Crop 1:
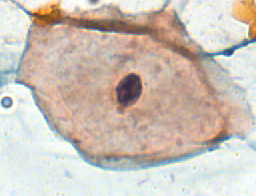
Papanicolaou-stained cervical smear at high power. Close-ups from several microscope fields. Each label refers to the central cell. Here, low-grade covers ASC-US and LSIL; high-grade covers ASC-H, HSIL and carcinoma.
Interpretation: negative (NILM).
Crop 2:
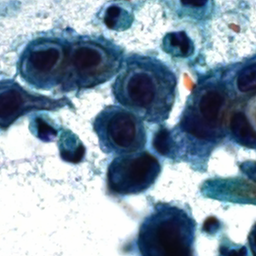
Interpretation: high-grade squamous abnormality (ASC-H, HSIL or carcinoma).
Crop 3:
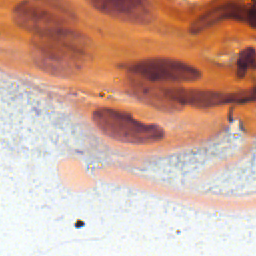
Interpretation: atypical or low-grade squamous change (ASC-US or LSIL).
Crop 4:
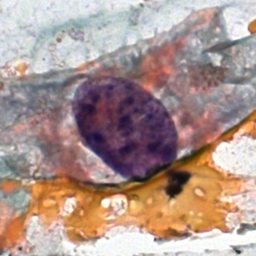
Atypical or low-grade squamous change (ASC-US or LSIL).
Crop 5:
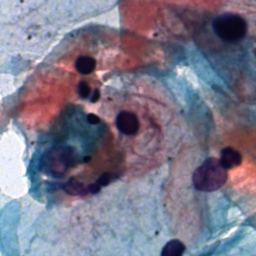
Negative (NILM).
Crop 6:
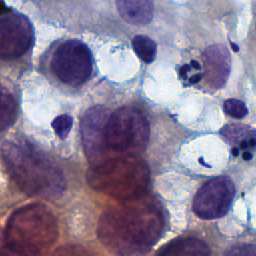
Interpretation: high-grade squamous abnormality (ASC-H, HSIL or carcinoma).
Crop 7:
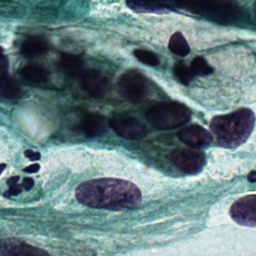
Classified as high-grade squamous abnormality (ASC-H, HSIL or carcinoma).
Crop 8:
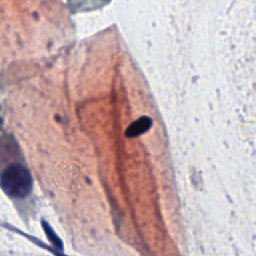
Classified as negative (NILM).